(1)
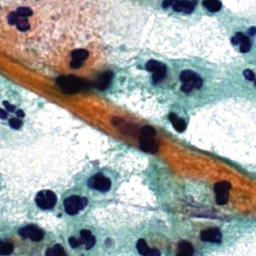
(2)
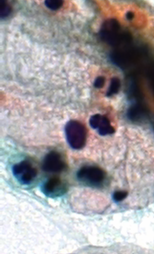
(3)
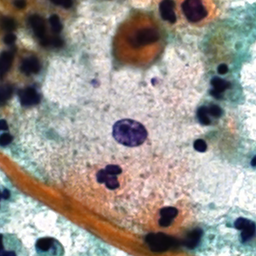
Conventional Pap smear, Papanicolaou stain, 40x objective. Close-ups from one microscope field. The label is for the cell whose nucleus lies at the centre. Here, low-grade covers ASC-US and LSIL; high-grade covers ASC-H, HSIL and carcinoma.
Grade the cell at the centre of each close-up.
Image 1: high-grade range, ASC-H to squamous cell carcinoma
Image 2: NILM
Image 3: NILM